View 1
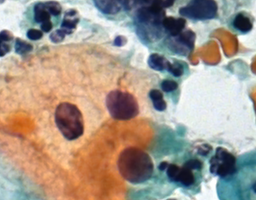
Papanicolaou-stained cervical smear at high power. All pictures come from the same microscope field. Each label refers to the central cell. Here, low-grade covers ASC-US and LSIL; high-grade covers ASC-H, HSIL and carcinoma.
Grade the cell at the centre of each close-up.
Interpretation: NILM.
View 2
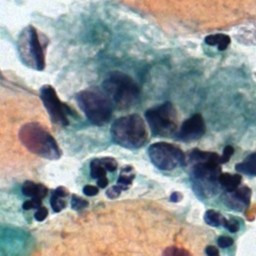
NILM.
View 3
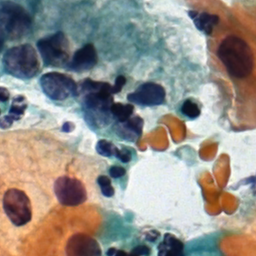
NILM.
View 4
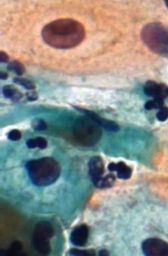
Interpretation: NILM.
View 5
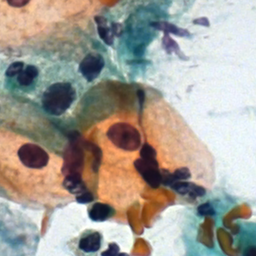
Read as NILM.
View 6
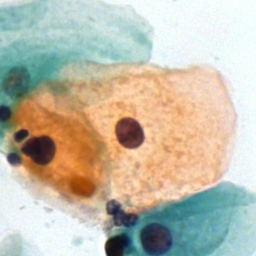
NILM.
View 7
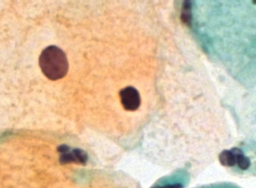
Classified as NILM.
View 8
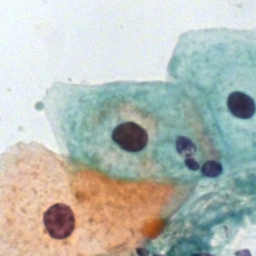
Classified as NILM.